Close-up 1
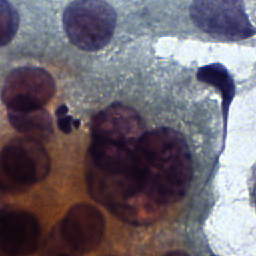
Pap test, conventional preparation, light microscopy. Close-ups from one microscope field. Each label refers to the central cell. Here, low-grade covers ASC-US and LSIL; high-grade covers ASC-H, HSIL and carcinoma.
{"grade": "high-grade"}
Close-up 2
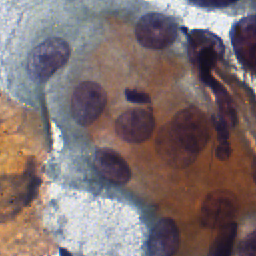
{"grade": "low-grade"}
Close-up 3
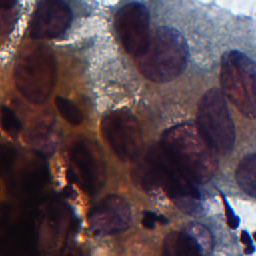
{"grade": "high-grade"}
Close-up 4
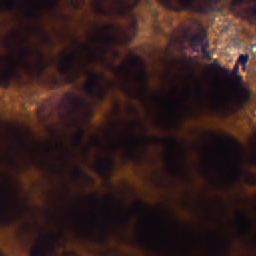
{"grade": "high-grade"}
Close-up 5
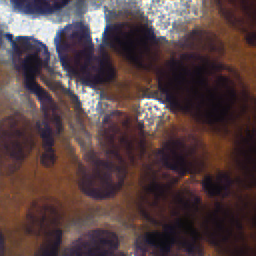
{"grade": "high-grade"}